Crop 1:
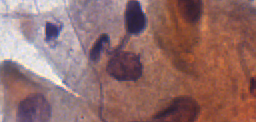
Cervical cytology (conventional smear), Papanicolaou stain.
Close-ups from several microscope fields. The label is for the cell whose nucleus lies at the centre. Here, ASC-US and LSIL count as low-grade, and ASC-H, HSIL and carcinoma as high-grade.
Classified as negative (NILM).
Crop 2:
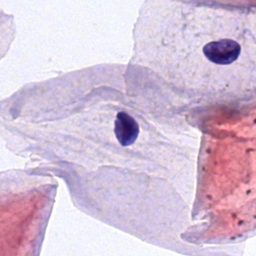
Negative (NILM).
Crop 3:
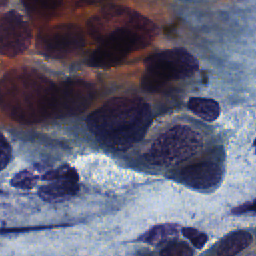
High-grade squamous abnormality (ASC-H, HSIL or carcinoma).
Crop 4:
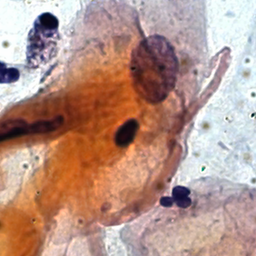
Read as negative (NILM).
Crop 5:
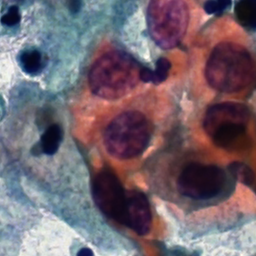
Read as high-grade squamous abnormality (ASC-H, HSIL or carcinoma).
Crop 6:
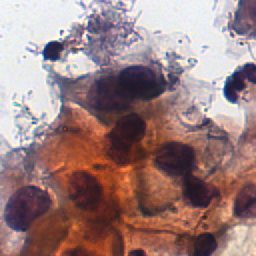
Interpretation: atypical or low-grade squamous change (ASC-US or LSIL).
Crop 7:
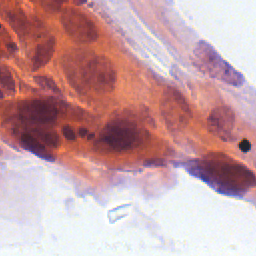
Classified as atypical or low-grade squamous change (ASC-US or LSIL).
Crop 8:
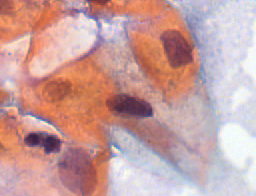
Read as negative (NILM).